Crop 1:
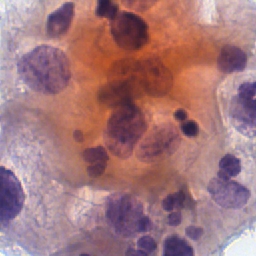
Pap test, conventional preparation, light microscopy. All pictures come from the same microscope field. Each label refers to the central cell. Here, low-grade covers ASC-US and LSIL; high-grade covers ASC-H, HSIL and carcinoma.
Grade: atypical or low-grade squamous change (ASC-US or LSIL)
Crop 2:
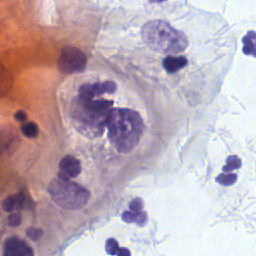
Grade: atypical or low-grade squamous change (ASC-US or LSIL)
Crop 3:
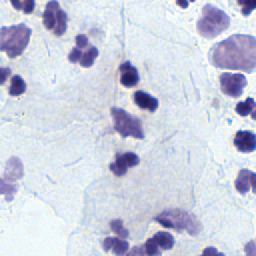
Grade: NILM
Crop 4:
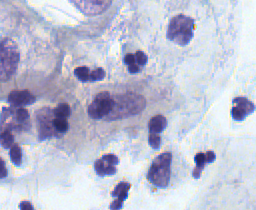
Grade: atypical or low-grade squamous change (ASC-US or LSIL)
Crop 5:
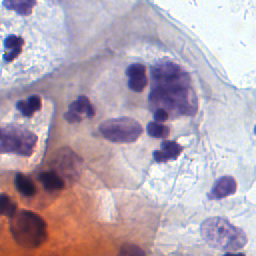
Grade: atypical or low-grade squamous change (ASC-US or LSIL)
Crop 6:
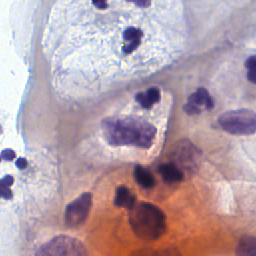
Grade: atypical or low-grade squamous change (ASC-US or LSIL)
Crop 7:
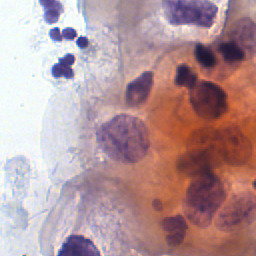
Grade: atypical or low-grade squamous change (ASC-US or LSIL)
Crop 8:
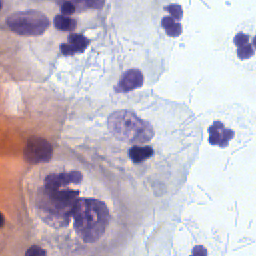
Grade: NILM